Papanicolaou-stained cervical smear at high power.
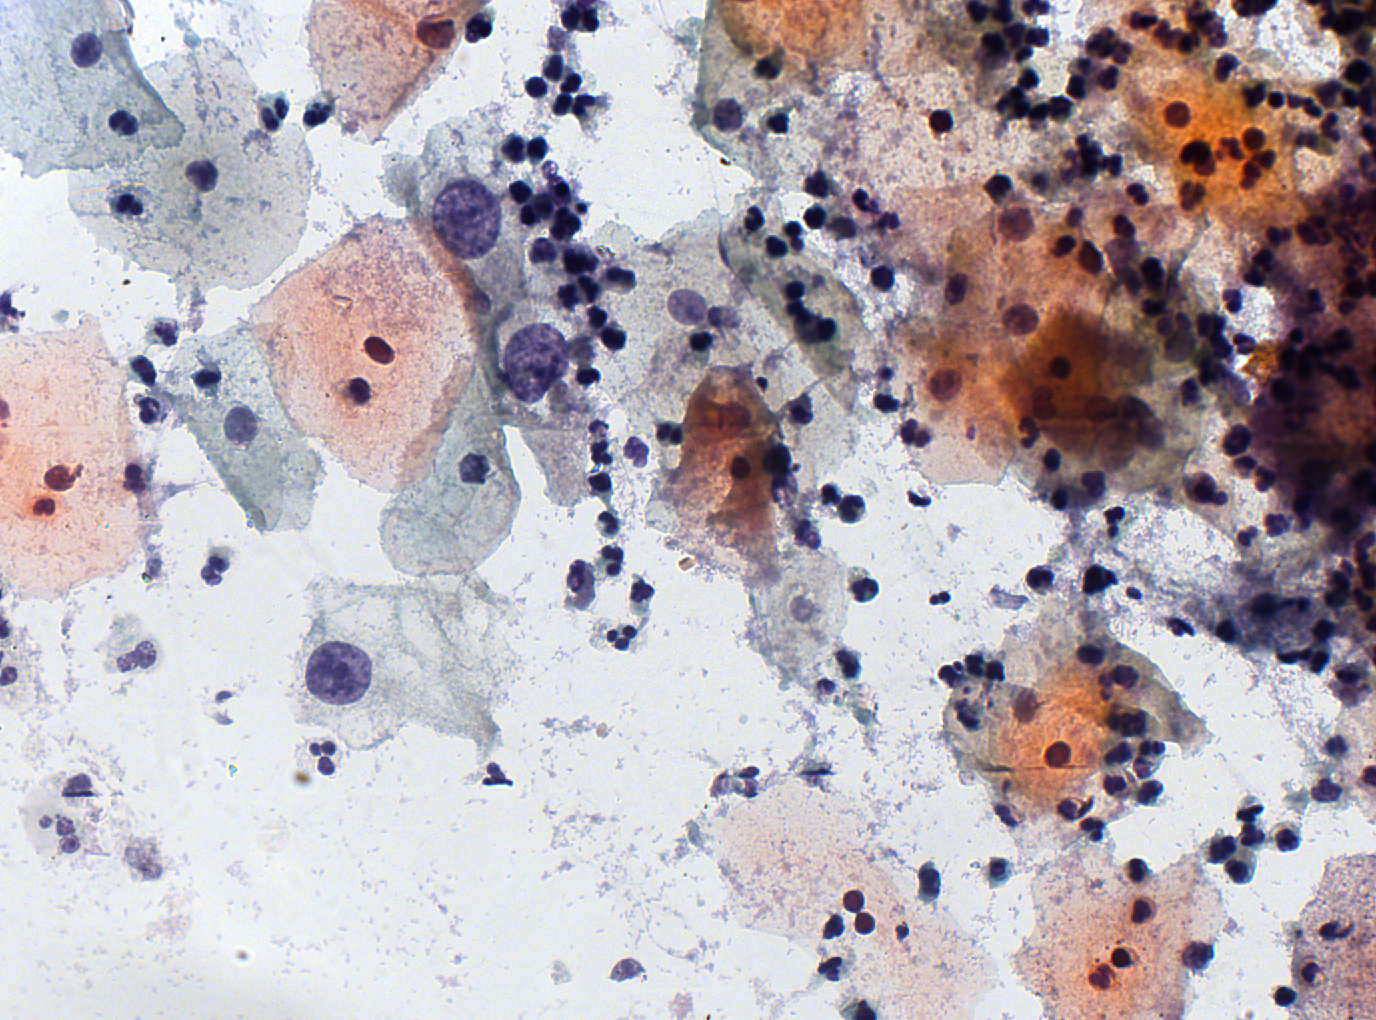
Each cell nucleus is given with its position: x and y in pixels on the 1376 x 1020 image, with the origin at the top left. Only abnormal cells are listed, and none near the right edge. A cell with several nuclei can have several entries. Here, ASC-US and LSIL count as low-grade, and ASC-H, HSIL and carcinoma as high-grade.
- x=468, y=217: low-grade
- x=534, y=360: low-grade
- x=345, y=675: low-grade
Highest grade among these cells: low-grade range, ASC-US to LSIL.